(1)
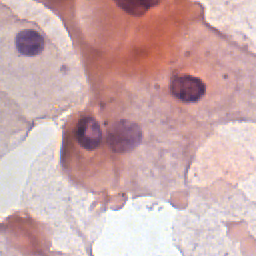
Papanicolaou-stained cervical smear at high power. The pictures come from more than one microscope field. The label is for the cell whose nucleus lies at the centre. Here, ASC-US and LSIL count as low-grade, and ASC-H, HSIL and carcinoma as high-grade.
Grade: negative (NILM)
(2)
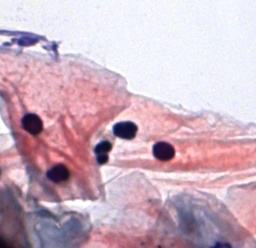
Grade: negative (NILM)
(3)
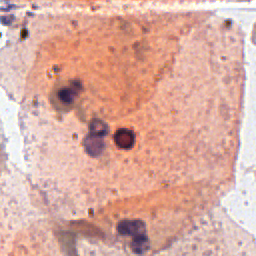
Grade: negative (NILM)
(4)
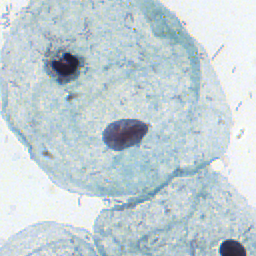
Grade: negative (NILM)